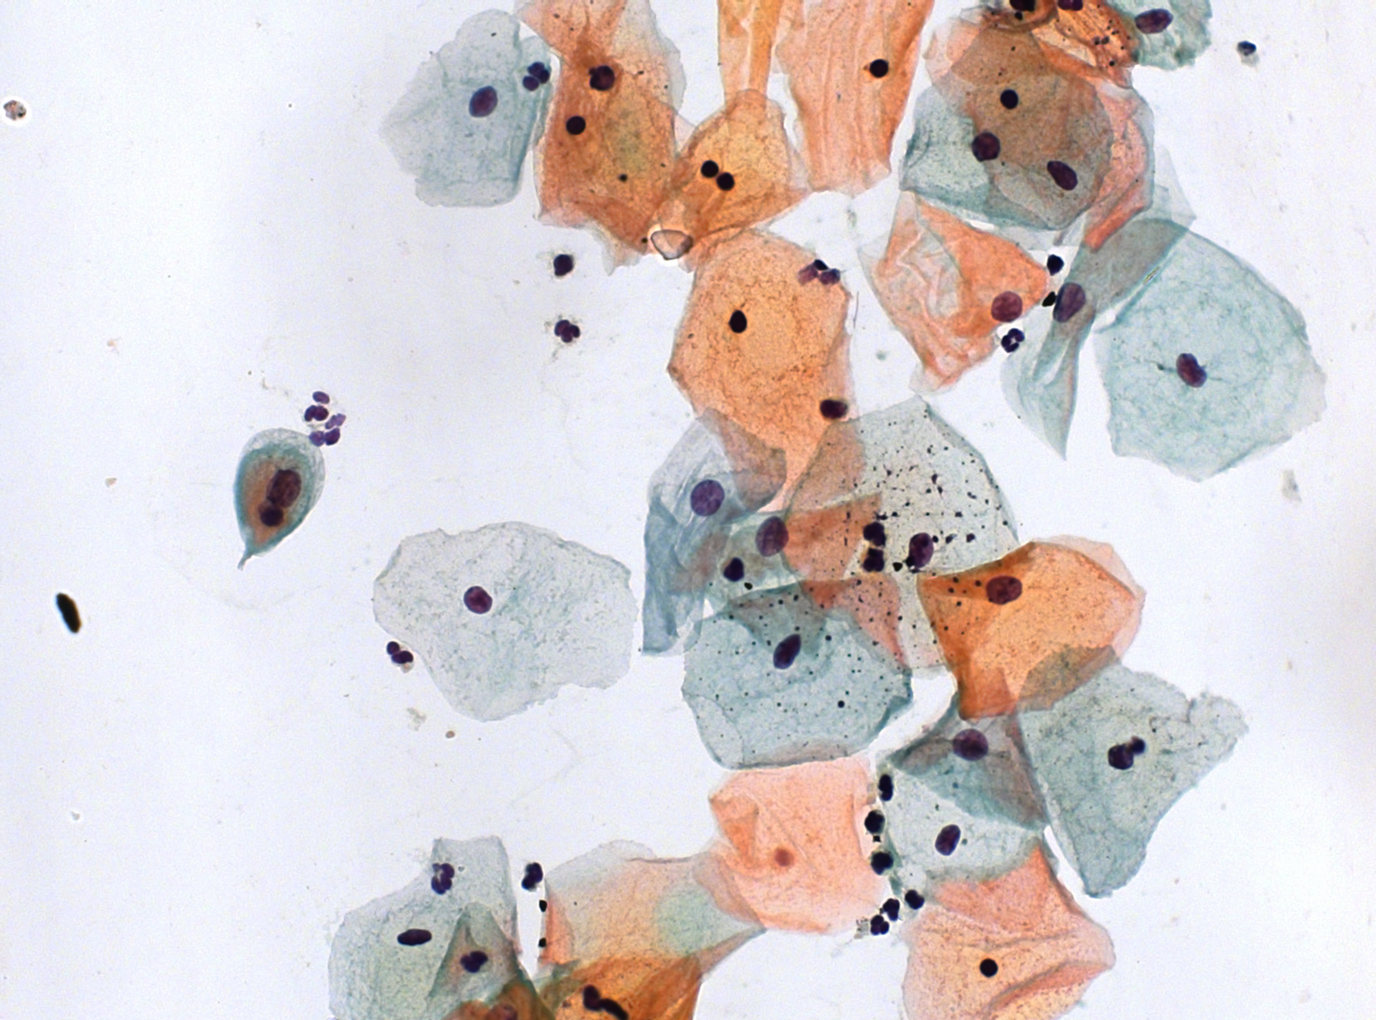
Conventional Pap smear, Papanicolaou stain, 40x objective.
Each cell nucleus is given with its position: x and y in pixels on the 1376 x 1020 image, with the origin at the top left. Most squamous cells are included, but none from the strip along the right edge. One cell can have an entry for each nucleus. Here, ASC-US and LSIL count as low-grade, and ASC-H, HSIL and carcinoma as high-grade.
1. NILM: x=1154, y=23
2. NILM: x=874, y=72
3. NILM: x=610, y=74
4. NILM: x=1008, y=93
5. NILM: x=492, y=102
6. NILM: x=584, y=117
7. NILM: x=983, y=142
8. NILM: x=1057, y=173
9. NILM: x=720, y=182
10. NILM: x=1068, y=293
11. NILM: x=1008, y=314
12. NILM: x=740, y=323
13. NILM: x=1192, y=363
14. NILM: x=840, y=403
15. NILM: x=288, y=482
16. NILM: x=707, y=495
17. NILM: x=922, y=537
18. NILM: x=779, y=539
19. NILM: x=1002, y=590
20. NILM: x=478, y=597
21. NILM: x=788, y=645
22. NILM: x=975, y=749
23. NILM: x=1115, y=754
24. NILM: x=949, y=837
25. NILM: x=413, y=937
26. NILM: x=995, y=967
Listed nuclei by grade: 26 NILM.
Highest grade among these cells: negative for intraepithelial lesion or malignancy (NILM).